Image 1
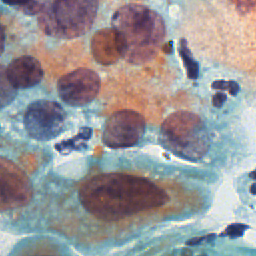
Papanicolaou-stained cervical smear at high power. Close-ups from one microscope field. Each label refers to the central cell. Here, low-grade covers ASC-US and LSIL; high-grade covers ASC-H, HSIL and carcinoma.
Classified as high-grade.
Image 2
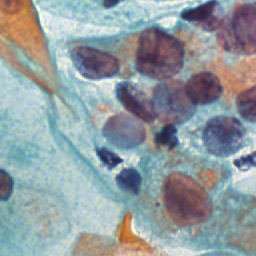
High-grade.